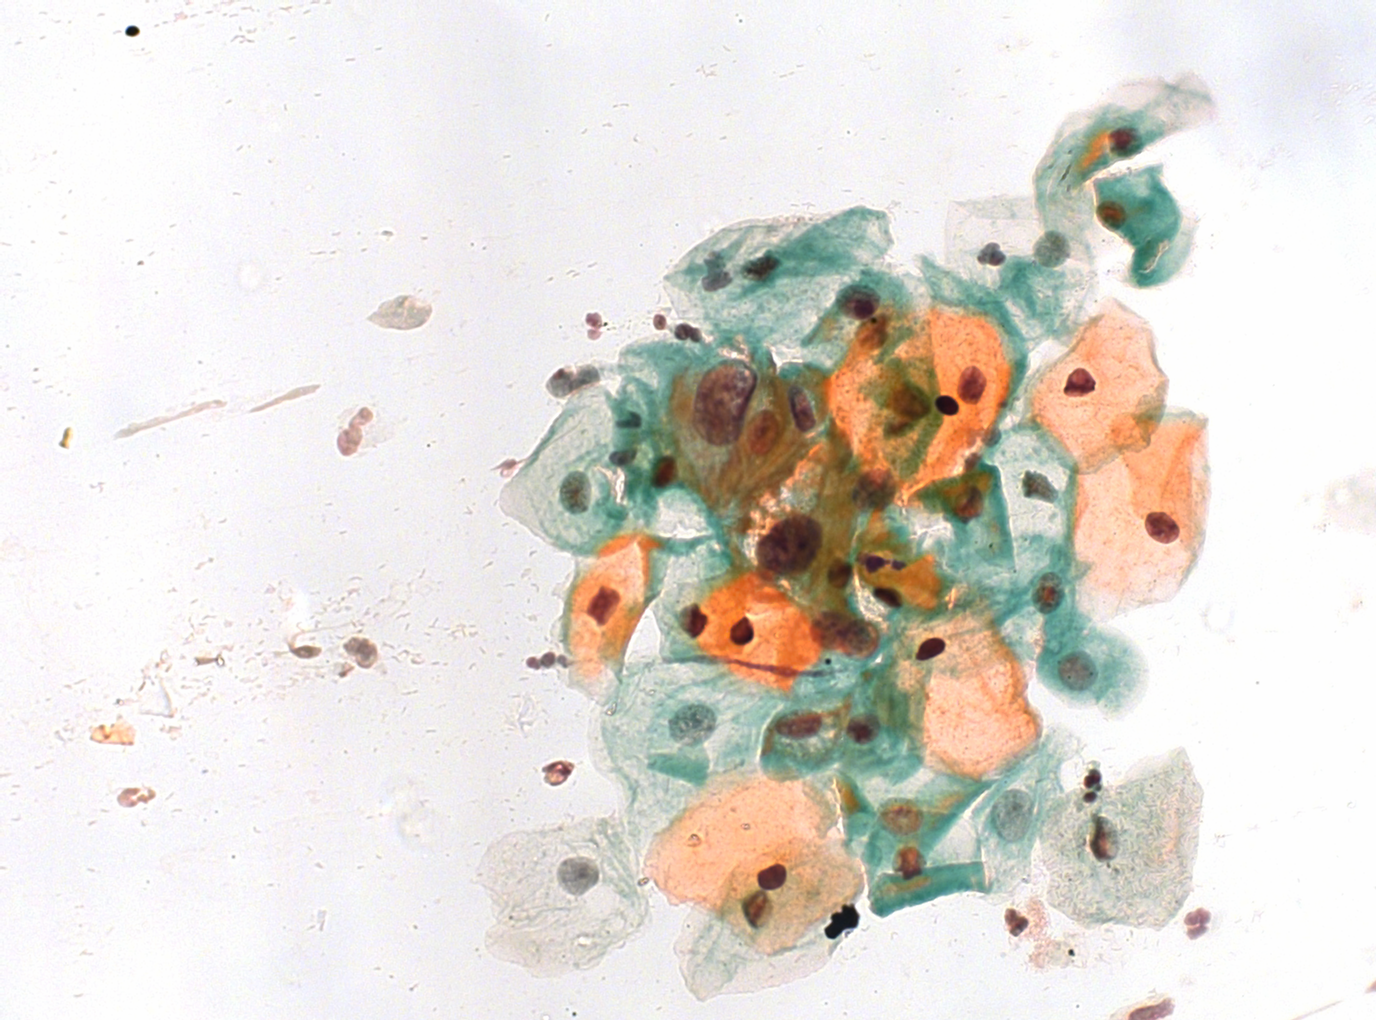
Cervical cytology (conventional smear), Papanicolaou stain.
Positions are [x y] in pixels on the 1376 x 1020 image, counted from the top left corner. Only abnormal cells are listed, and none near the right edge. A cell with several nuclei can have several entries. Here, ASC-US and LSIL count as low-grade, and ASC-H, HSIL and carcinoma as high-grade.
Low-grade: [723 403]; [790 549]
Most severe finding listed: low-grade range, ASC-US to LSIL.